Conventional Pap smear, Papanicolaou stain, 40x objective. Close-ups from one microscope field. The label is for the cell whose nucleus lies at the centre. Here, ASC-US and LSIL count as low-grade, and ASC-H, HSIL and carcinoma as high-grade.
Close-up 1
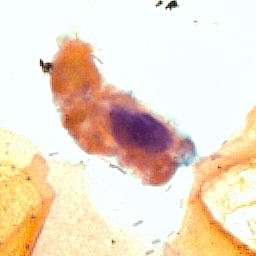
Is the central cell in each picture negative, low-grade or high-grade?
Classified as low-grade.
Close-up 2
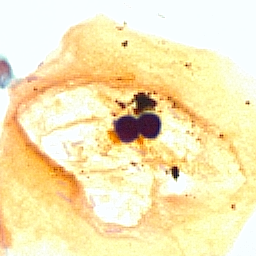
Classified as low-grade.
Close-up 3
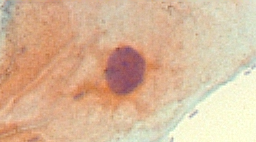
Seen here: NILM.